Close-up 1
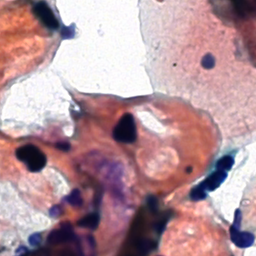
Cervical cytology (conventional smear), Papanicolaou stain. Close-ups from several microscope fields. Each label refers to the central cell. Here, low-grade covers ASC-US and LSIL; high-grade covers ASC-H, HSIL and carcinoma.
Grade: atypical or low-grade squamous change (ASC-US or LSIL)
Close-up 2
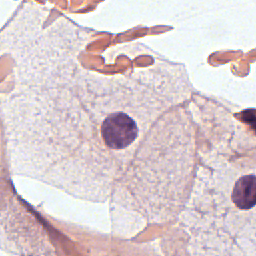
Grade: NILM
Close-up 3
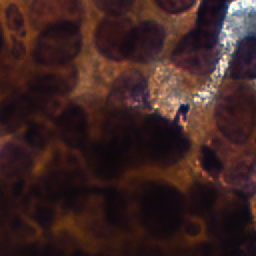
Grade: high-grade (ASC-H or worse)